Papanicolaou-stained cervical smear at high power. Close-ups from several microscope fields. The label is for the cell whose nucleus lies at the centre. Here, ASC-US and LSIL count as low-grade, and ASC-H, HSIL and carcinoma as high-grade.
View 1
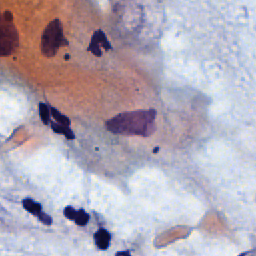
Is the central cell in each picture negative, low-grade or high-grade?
Read as negative (NILM).
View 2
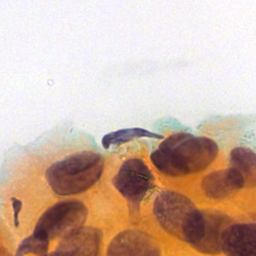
Classified as high-grade squamous abnormality (ASC-H, HSIL or carcinoma).